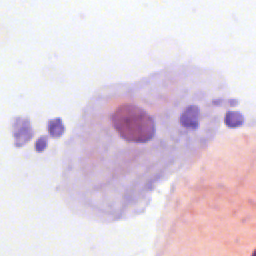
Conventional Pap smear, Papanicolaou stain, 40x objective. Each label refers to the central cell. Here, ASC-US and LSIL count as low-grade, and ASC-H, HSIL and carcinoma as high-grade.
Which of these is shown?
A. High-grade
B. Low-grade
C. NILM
C. NILM